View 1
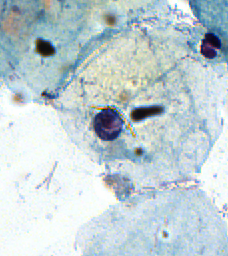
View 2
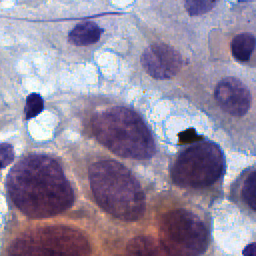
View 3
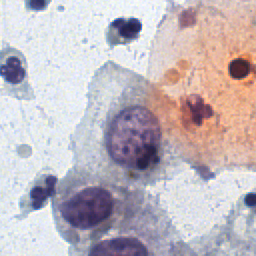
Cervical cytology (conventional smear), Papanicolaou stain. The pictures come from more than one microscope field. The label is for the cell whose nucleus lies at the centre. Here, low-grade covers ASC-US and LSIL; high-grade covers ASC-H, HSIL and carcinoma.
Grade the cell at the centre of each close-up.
View 1: negative (NILM)
View 2: high-grade range, ASC-H to squamous cell carcinoma
View 3: low-grade